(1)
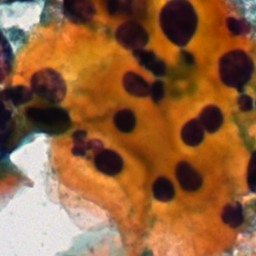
Papanicolaou-stained cervical smear at high power.
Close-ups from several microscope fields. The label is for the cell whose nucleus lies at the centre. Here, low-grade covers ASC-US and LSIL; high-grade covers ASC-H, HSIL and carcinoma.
Atypical or low-grade squamous change (ASC-US or LSIL).
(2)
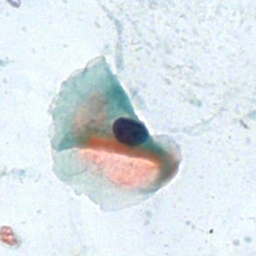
Interpretation: NILM.
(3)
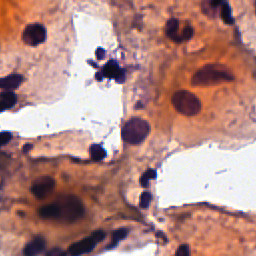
Classified as NILM.
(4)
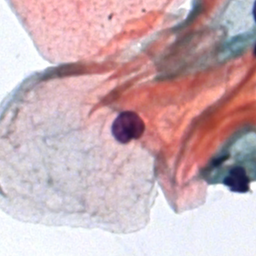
Interpretation: NILM.
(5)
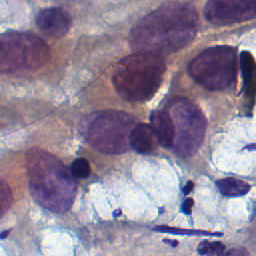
Read as high-grade.